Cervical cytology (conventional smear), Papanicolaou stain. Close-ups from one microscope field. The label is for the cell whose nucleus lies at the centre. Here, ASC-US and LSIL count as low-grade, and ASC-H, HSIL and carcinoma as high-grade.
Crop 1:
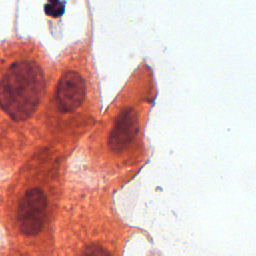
Grade: low-grade (ASC-US or LSIL)
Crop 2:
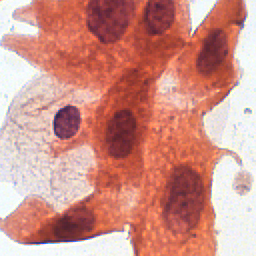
Grade: low-grade (ASC-US or LSIL)
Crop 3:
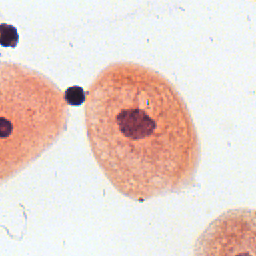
Grade: negative for intraepithelial lesion or malignancy (NILM)